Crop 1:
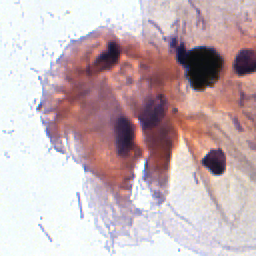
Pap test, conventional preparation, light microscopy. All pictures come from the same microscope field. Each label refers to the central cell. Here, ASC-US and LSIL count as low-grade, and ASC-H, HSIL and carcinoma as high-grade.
Read as negative for intraepithelial lesion or malignancy (NILM).
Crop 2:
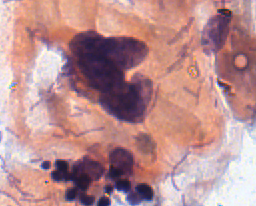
Read as low-grade.
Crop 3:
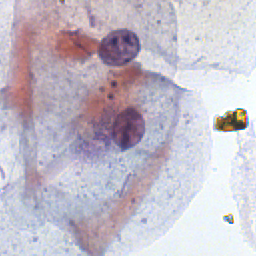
Classified as negative for intraepithelial lesion or malignancy (NILM).
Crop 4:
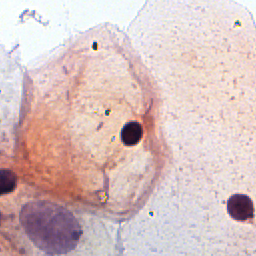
Read as negative for intraepithelial lesion or malignancy (NILM).
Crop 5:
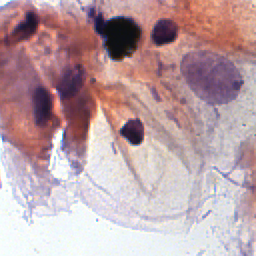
Seen here: negative for intraepithelial lesion or malignancy (NILM).
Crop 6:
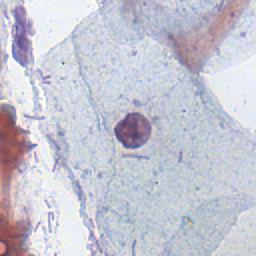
Classified as negative for intraepithelial lesion or malignancy (NILM).